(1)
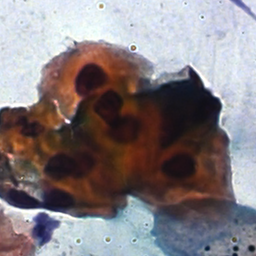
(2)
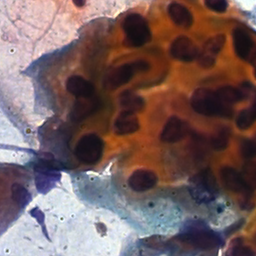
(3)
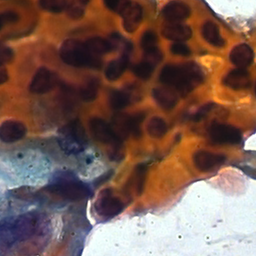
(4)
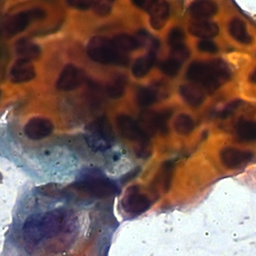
Conventional Pap smear, Papanicolaou stain, 40x objective.
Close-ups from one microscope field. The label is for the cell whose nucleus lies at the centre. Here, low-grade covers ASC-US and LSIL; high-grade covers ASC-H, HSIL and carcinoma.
Image 1: low-grade
Image 2: low-grade
Image 3: low-grade
Image 4: low-grade